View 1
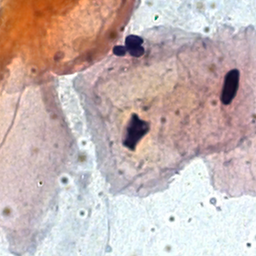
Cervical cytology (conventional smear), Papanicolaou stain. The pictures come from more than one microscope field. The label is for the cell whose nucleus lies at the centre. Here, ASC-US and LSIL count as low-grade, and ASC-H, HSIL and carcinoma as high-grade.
Grade: negative (NILM)
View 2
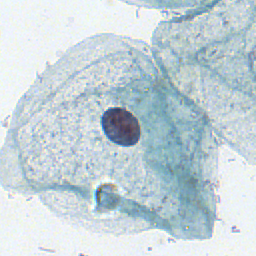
Grade: negative (NILM)
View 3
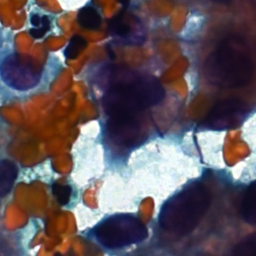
Grade: high-grade
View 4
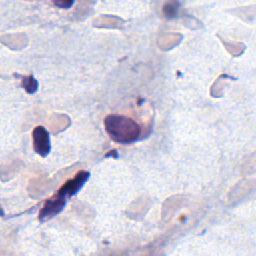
Grade: negative (NILM)
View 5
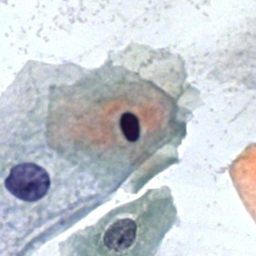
Grade: negative (NILM)